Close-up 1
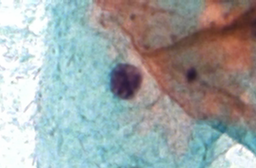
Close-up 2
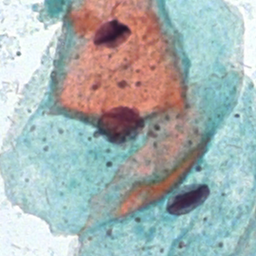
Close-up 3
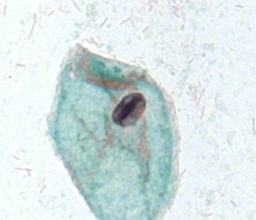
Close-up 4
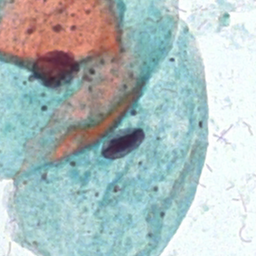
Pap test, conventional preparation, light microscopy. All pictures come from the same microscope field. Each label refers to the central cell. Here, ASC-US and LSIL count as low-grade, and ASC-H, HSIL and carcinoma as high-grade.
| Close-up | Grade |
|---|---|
| 1 | negative (NILM) |
| 2 | negative (NILM) |
| 3 | negative (NILM) |
| 4 | negative (NILM) |